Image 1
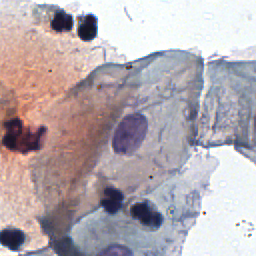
Conventional Pap smear, Papanicolaou stain, 40x objective.
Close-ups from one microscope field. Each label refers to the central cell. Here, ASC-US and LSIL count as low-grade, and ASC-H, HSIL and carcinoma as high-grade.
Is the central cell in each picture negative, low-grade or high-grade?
NILM.
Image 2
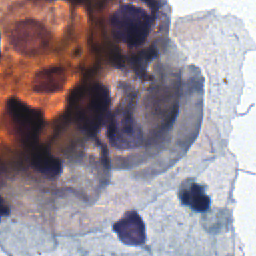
Low-grade (ASC-US or LSIL).
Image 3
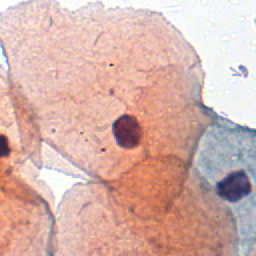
Read as NILM.
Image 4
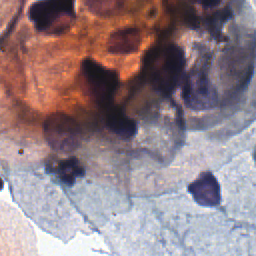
Read as low-grade (ASC-US or LSIL).
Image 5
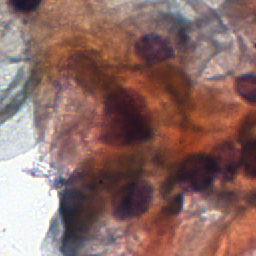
Read as low-grade (ASC-US or LSIL).